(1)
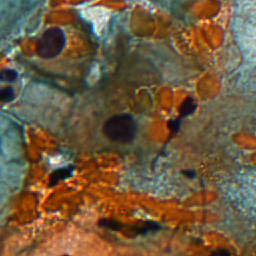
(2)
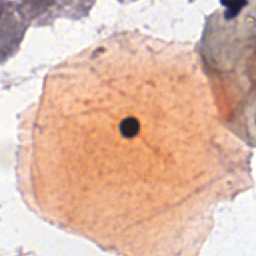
Conventional Pap smear, Papanicolaou stain, 40x objective.
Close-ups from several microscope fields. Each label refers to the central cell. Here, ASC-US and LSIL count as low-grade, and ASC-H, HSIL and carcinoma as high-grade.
Image 1: negative for intraepithelial lesion or malignancy (NILM)
Image 2: negative for intraepithelial lesion or malignancy (NILM)